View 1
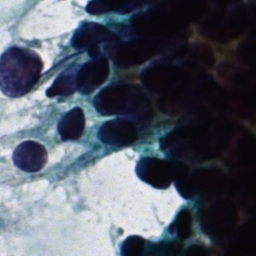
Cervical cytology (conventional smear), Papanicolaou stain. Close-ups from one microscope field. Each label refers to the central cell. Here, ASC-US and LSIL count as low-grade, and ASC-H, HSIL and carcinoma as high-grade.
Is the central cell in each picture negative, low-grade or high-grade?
Read as high-grade range, ASC-H to squamous cell carcinoma.
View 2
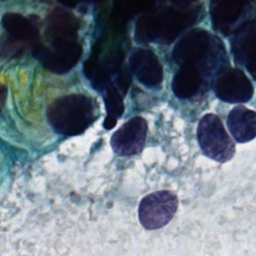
Classified as high-grade range, ASC-H to squamous cell carcinoma.
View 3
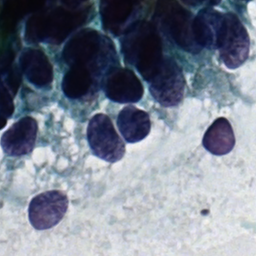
High-grade range, ASC-H to squamous cell carcinoma.
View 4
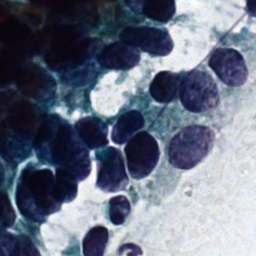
High-grade range, ASC-H to squamous cell carcinoma.